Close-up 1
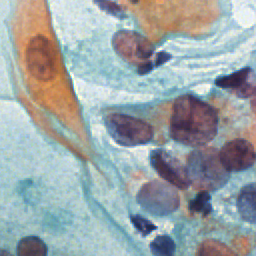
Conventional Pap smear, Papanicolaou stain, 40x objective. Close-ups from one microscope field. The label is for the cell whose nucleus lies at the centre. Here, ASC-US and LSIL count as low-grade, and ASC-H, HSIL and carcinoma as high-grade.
Classified as high-grade (ASC-H or worse).
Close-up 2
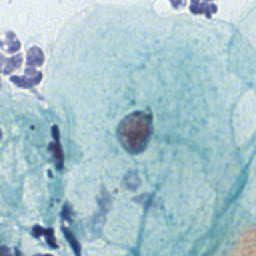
Classified as negative for intraepithelial lesion or malignancy (NILM).